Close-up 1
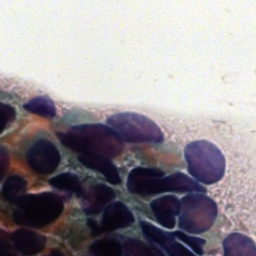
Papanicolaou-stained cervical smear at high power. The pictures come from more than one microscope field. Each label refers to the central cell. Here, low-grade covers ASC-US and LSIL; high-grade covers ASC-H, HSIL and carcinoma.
Seen here: high-grade squamous abnormality (ASC-H, HSIL or carcinoma).
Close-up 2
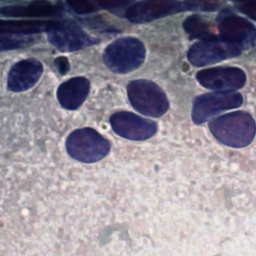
Seen here: high-grade squamous abnormality (ASC-H, HSIL or carcinoma).
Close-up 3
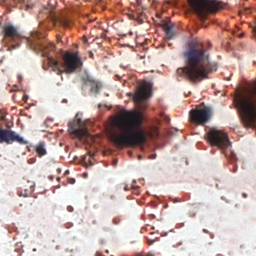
Read as atypical or low-grade squamous change (ASC-US or LSIL).
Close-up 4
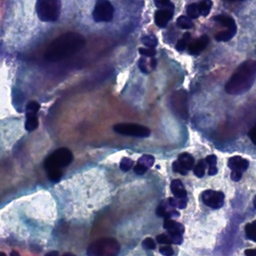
Read as negative for intraepithelial lesion or malignancy (NILM).
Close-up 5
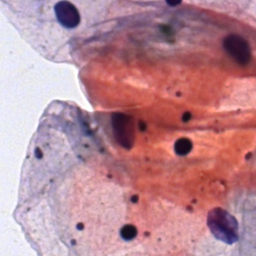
Negative for intraepithelial lesion or malignancy (NILM).